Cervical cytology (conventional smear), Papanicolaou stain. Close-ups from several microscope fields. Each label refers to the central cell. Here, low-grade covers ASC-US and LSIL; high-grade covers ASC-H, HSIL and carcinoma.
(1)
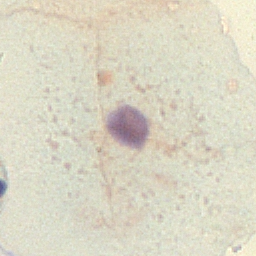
Interpretation: negative (NILM).
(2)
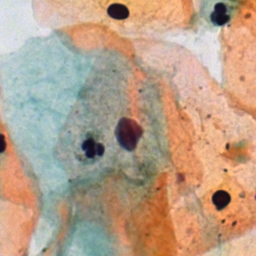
Interpretation: negative (NILM).
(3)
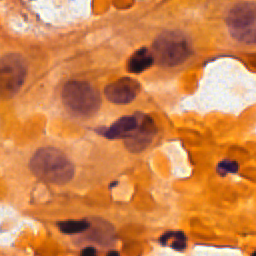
Seen here: negative (NILM).
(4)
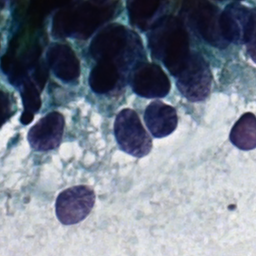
Seen here: high-grade range, ASC-H to squamous cell carcinoma.
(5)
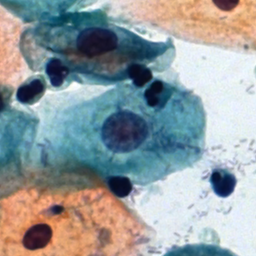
Seen here: negative (NILM).
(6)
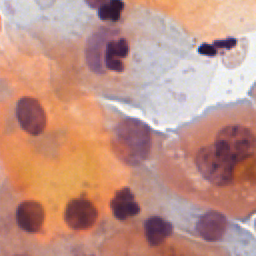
Read as negative (NILM).